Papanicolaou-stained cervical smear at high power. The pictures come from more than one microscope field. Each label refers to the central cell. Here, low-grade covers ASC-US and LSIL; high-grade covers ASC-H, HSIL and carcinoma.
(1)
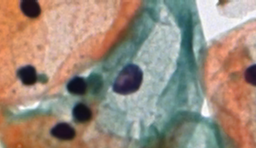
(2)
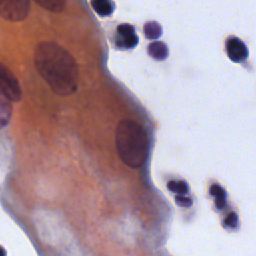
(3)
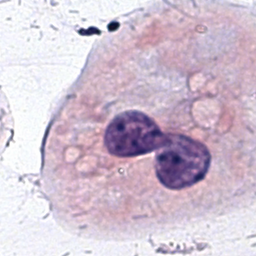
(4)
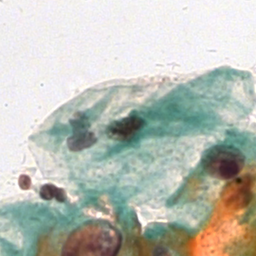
Image 1: negative (NILM)
Image 2: low-grade
Image 3: low-grade
Image 4: negative (NILM)